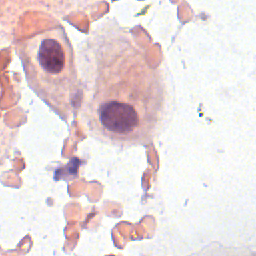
Cervical cytology (conventional smear), Papanicolaou stain.
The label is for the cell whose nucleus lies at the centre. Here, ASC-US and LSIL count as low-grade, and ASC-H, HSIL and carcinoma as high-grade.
Grade: negative (NILM)